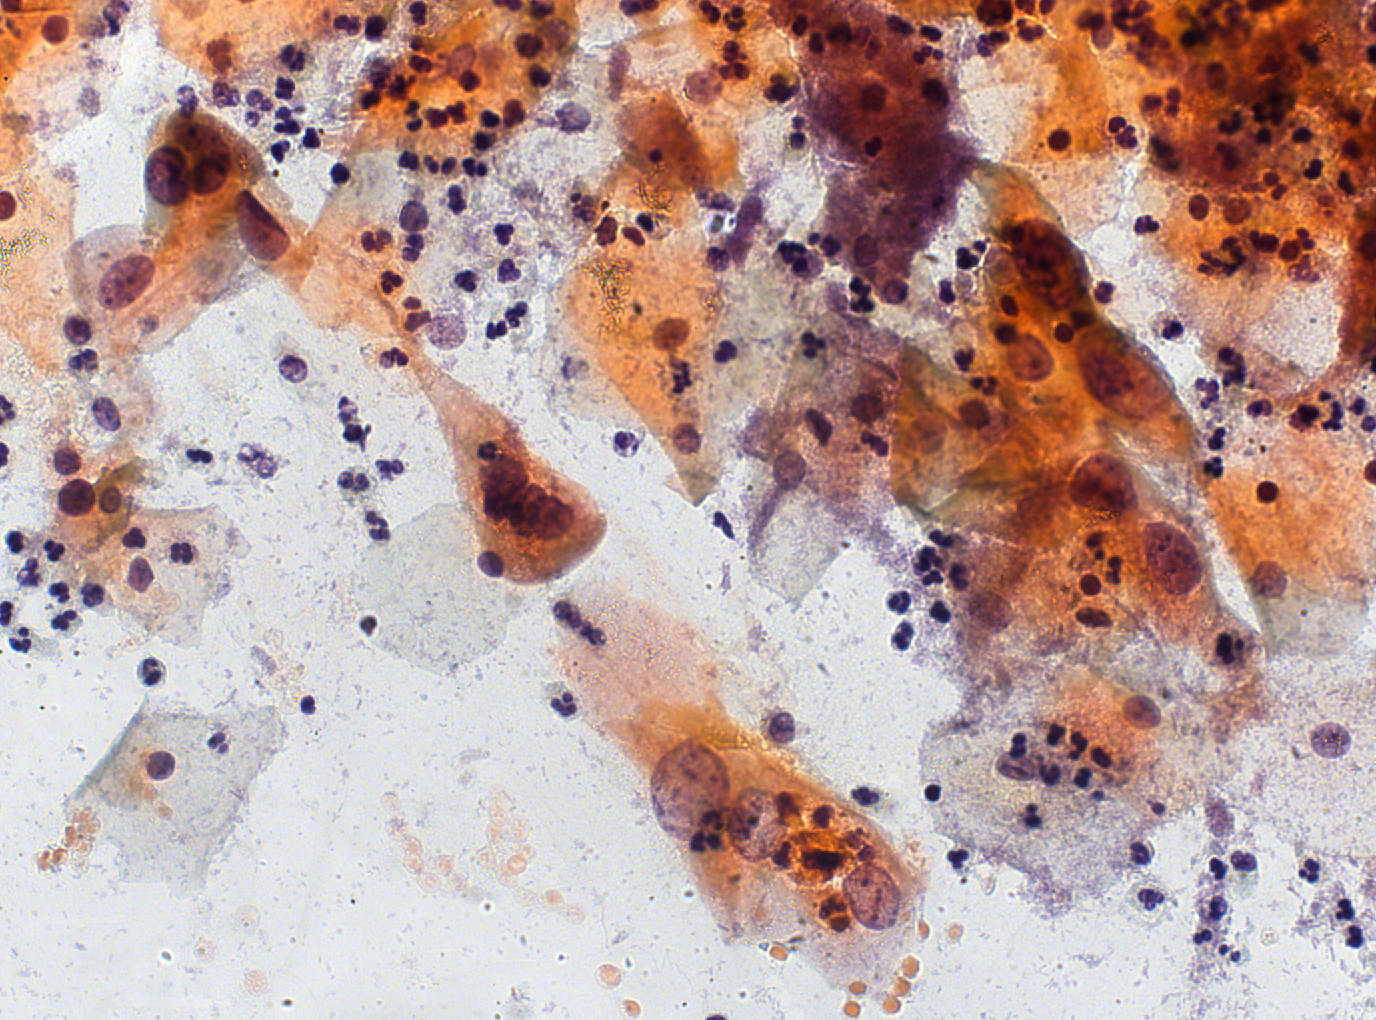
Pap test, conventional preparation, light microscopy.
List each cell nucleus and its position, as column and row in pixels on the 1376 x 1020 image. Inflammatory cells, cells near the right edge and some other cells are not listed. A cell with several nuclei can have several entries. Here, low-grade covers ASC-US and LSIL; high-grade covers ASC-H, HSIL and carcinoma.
Low-grade range, ASC-US to LSIL: column 200, row 159; column 172, row 177; column 255, row 225; column 1044, row 263; column 132, row 275; column 1128, row 379; column 505, row 468; column 1112, row 491; column 529, row 510; column 548, row 524; column 1185, row 564; column 687, row 795; column 759, row 829; column 875, row 899
Negative (NILM): column 55, row 28; column 1103, row 37; column 463, row 53; column 713, row 80; column 1219, row 87; column 878, row 102; column 1064, row 140; column 1198, row 200; column 5, row 207; column 1239, row 213; column 410, row 214; column 867, row 250; column 447, row 335; column 674, row 337; column 1027, row 362; column 875, row 407; column 977, row 411; column 927, row 427; column 989, row 429; column 690, row 440; column 788, row 468; column 1268, row 490; column 84, row 494; column 115, row 498; column 488, row 565; column 145, row 577; column 1097, row 583; column 993, row 617; column 1154, row 703; column 790, row 730; column 157, row 763; column 1025, row 767
Listed nuclei by grade: 32 NILM and 14 low-grade.
Most severe finding listed: low-grade (ASC-US or LSIL).